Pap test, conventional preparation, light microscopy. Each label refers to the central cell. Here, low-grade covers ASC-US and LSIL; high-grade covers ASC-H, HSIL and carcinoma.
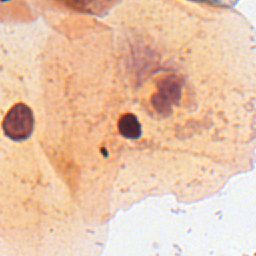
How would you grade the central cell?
Read as negative for intraepithelial lesion or malignancy (NILM).